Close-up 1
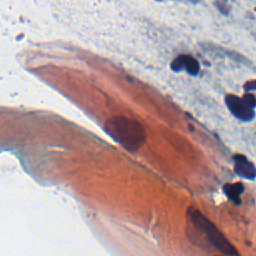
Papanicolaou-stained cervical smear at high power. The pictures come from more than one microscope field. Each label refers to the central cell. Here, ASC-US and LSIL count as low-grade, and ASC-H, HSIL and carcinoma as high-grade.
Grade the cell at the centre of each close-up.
Read as low-grade range, ASC-US to LSIL.
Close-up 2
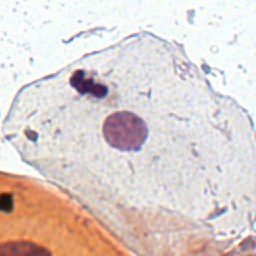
Read as negative (NILM).
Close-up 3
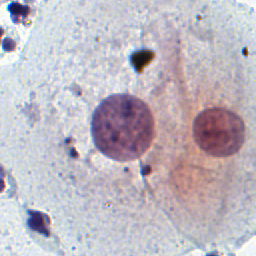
Interpretation: low-grade range, ASC-US to LSIL.
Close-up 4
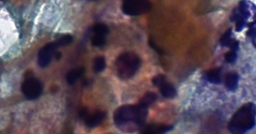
Interpretation: negative (NILM).
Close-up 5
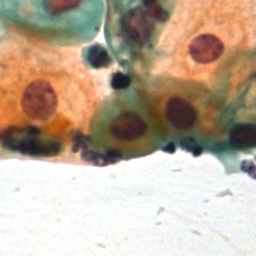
Interpretation: negative (NILM).